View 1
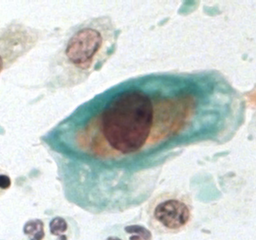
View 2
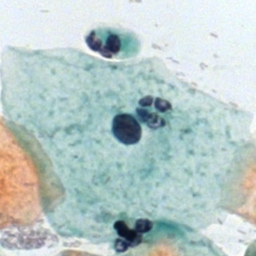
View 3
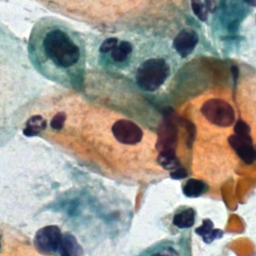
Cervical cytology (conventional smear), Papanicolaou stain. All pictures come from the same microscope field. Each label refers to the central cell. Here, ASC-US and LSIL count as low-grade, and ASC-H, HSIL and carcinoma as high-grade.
View 1: low-grade
View 2: negative for intraepithelial lesion or malignancy (NILM)
View 3: negative for intraepithelial lesion or malignancy (NILM)